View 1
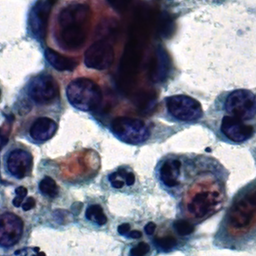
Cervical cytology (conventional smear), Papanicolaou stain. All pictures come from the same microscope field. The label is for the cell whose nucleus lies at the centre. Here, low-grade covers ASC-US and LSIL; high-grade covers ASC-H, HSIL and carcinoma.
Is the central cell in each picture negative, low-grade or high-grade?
Interpretation: high-grade squamous abnormality (ASC-H, HSIL or carcinoma).
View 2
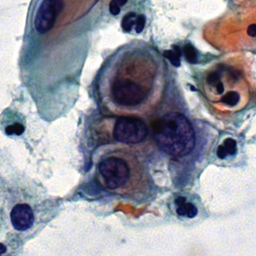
Seen here: high-grade squamous abnormality (ASC-H, HSIL or carcinoma).
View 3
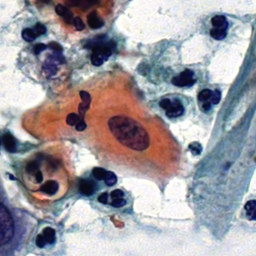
Interpretation: atypical or low-grade squamous change (ASC-US or LSIL).
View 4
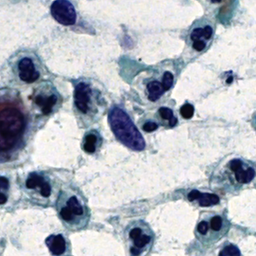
Read as high-grade squamous abnormality (ASC-H, HSIL or carcinoma).